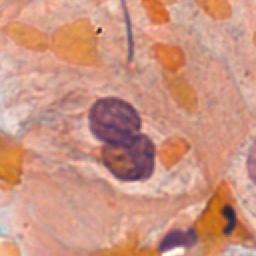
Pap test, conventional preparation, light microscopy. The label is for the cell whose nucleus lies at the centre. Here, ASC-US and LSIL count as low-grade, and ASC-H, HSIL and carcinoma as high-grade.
Seen here: low-grade (ASC-US or LSIL).